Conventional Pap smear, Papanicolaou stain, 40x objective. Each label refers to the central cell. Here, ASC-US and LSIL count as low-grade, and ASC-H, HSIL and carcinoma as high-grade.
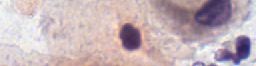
Read as negative for intraepithelial lesion or malignancy (NILM).